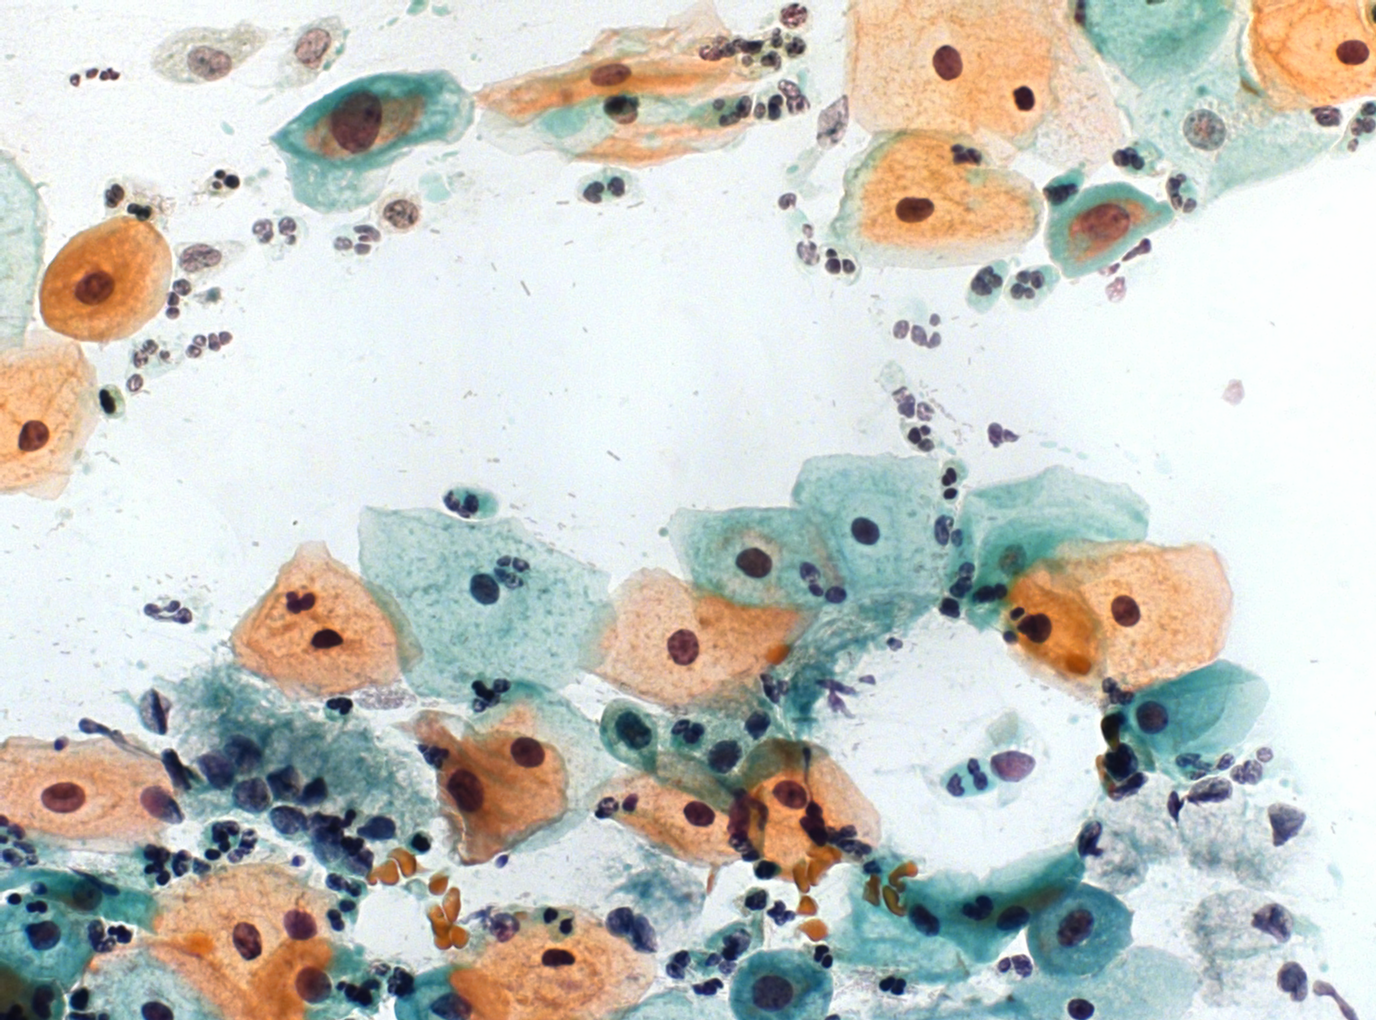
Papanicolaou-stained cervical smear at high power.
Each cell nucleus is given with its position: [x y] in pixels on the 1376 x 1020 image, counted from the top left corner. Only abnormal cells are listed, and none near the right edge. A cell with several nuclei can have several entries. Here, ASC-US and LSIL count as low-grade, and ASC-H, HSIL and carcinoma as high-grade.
1. Atypical or low-grade squamous change (ASC-US or LSIL): [357 120]
Most severe finding listed: low-grade range, ASC-US to LSIL.